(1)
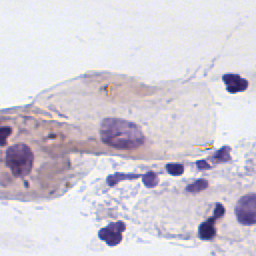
Pap test, conventional preparation, light microscopy.
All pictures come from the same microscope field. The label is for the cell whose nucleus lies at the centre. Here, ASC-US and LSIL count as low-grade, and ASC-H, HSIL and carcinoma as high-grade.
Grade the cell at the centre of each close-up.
Seen here: NILM.
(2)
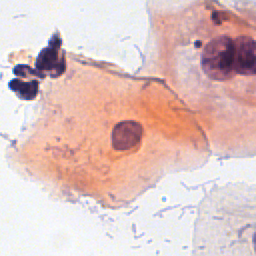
Read as NILM.
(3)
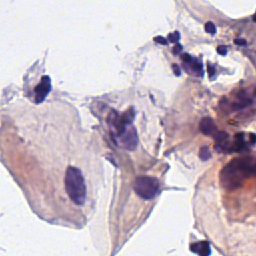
Read as NILM.
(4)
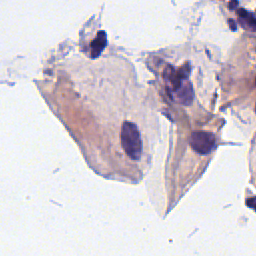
Classified as NILM.
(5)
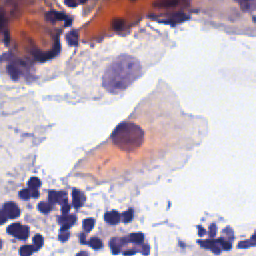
Read as NILM.